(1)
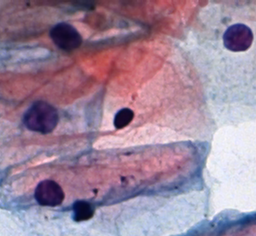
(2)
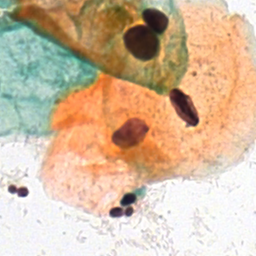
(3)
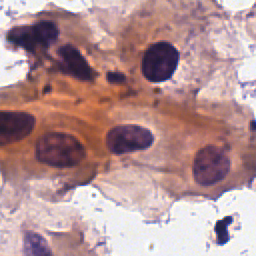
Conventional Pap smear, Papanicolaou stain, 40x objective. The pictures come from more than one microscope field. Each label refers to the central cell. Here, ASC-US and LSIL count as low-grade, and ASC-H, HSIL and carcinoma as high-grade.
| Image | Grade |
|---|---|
| 1 | NILM |
| 2 | NILM |
| 3 | atypical or low-grade squamous change (ASC-US or LSIL) |